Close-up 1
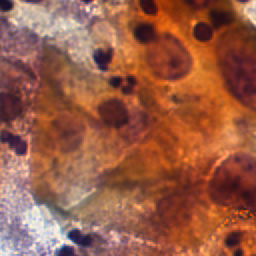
Cervical cytology (conventional smear), Papanicolaou stain.
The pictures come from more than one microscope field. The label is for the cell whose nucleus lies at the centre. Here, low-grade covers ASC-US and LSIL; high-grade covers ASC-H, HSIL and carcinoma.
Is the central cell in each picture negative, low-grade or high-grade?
Seen here: negative for intraepithelial lesion or malignancy (NILM).
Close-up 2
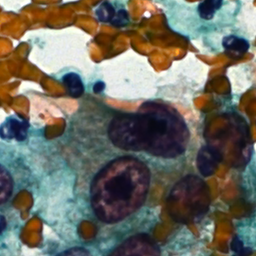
High-grade range, ASC-H to squamous cell carcinoma.
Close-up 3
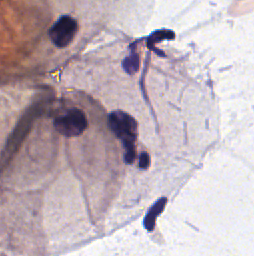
Seen here: negative for intraepithelial lesion or malignancy (NILM).
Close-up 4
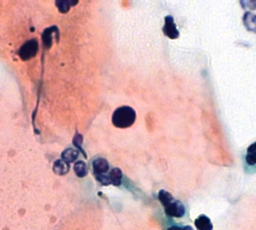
Read as negative for intraepithelial lesion or malignancy (NILM).